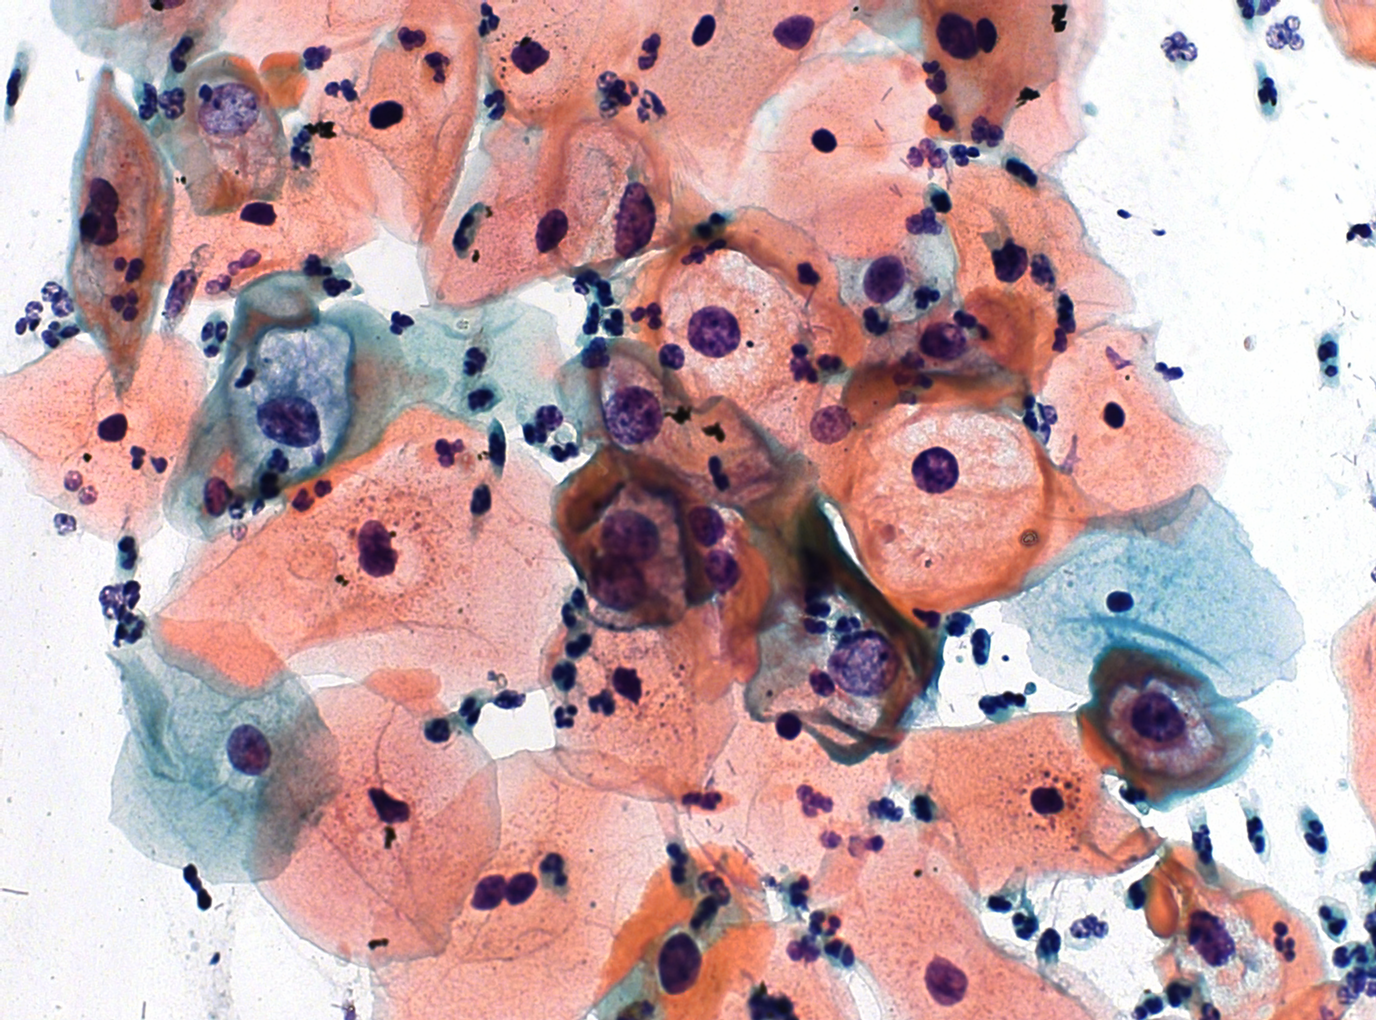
Cervical cytology (conventional smear), Papanicolaou stain.
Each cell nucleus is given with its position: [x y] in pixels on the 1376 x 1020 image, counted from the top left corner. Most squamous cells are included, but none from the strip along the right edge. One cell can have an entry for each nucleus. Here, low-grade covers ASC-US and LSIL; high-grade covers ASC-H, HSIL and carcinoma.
- [706 27]: NILM
- [798 29]: NILM
- [959 33]: low-grade
- [993 34]: low-grade
- [533 55]: NILM
- [387 110]: NILM
- [230 112]: low-grade
- [823 137]: NILM
- [105 196]: low-grade
- [258 212]: NILM
- [631 222]: low-grade
- [102 223]: low-grade
- [552 224]: NILM
- [1013 261]: low-grade
- [885 279]: low-grade
- [719 326]: low-grade
- [635 407]: low-grade
- [1113 409]: NILM
- [289 419]: low-grade
- [112 424]: NILM
- [832 424]: low-grade
- [938 467]: low-grade
- [218 498]: NILM
- [708 523]: low-grade
- [630 531]: low-grade
- [375 537]: low-grade
- [379 558]: low-grade
- [722 572]: low-grade
- [617 582]: low-grade
- [1119 600]: NILM
- [867 663]: low-grade
- [628 682]: NILM
- [1165 715]: low-grade
- [252 750]: low-grade
- [1048 798]: NILM
- [388 804]: NILM
- [525 884]: low-grade
- [493 894]: low-grade
- [1217 938]: low-grade
- [680 960]: low-grade
- [948 983]: low-grade
Listed nuclei by grade: 27 low-grade and 14 NILM.
Highest grade among these cells: low-grade (ASC-US or LSIL).